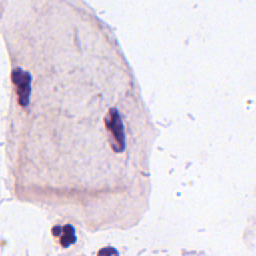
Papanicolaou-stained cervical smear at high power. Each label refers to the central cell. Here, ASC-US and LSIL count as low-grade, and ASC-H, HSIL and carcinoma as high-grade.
Negative (NILM).